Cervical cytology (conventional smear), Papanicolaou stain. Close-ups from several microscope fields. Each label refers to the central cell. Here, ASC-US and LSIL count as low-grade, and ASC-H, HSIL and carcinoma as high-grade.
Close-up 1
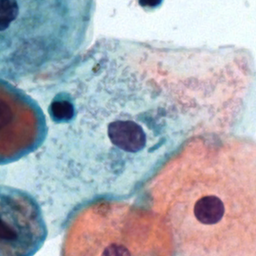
Grade: negative (NILM)
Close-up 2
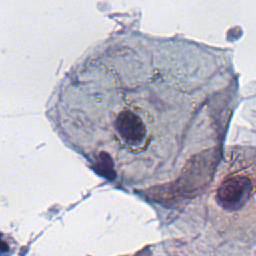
Grade: negative (NILM)
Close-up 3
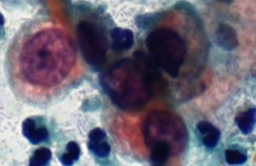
Grade: high-grade squamous abnormality (ASC-H, HSIL or carcinoma)
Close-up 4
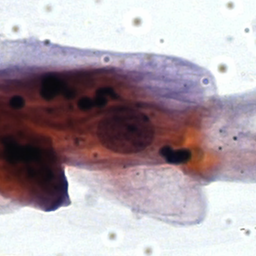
Grade: low-grade (ASC-US or LSIL)